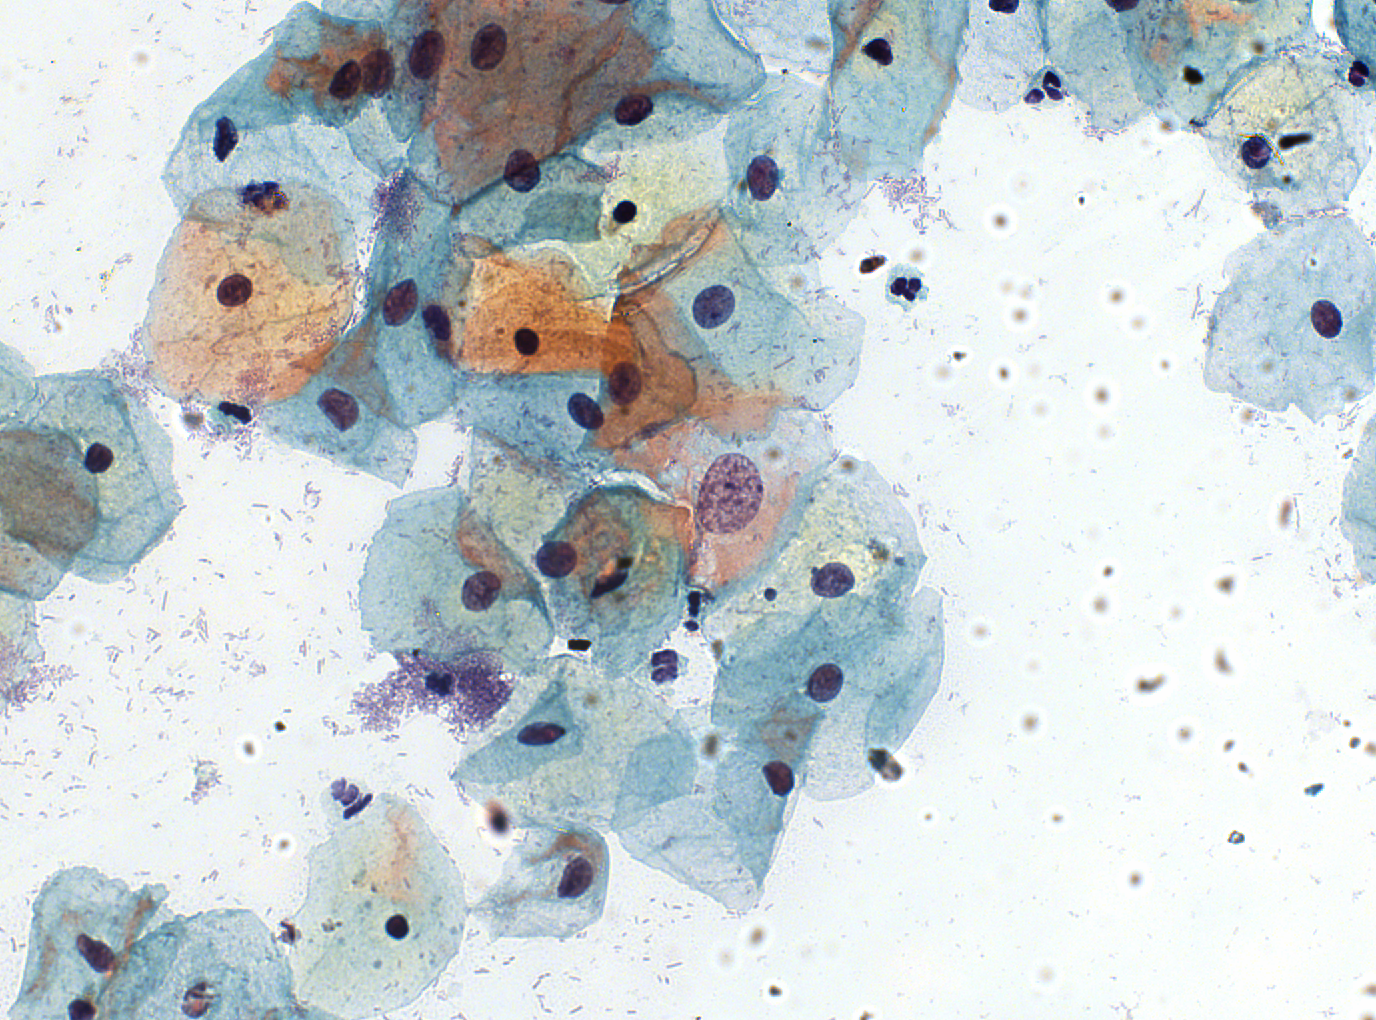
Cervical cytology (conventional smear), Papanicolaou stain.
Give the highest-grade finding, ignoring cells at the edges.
Low-grade range, ASC-US to LSIL.
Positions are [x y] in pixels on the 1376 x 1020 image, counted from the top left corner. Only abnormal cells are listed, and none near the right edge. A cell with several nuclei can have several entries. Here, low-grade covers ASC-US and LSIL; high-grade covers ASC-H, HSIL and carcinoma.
- [730 496]: low-grade